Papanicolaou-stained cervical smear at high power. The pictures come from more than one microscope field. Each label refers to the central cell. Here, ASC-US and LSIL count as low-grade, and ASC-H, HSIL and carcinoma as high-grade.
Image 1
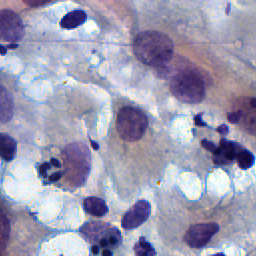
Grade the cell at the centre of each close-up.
Seen here: negative (NILM).
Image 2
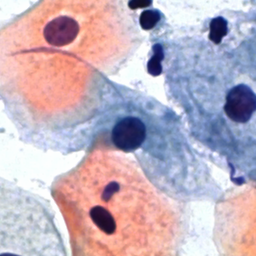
Read as negative (NILM).
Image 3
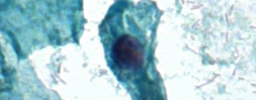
Classified as negative (NILM).
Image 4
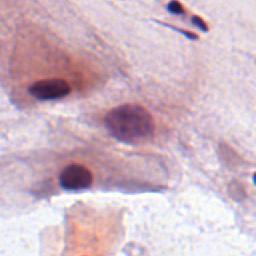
Interpretation: negative (NILM).
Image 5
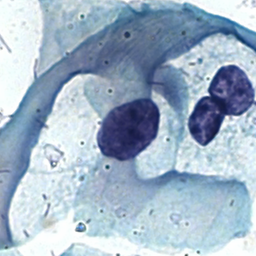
Seen here: low-grade.
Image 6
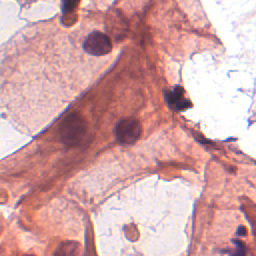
Seen here: negative (NILM).
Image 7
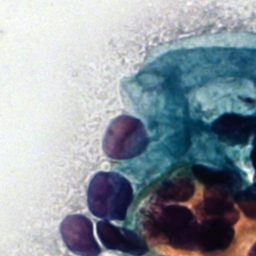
Seen here: high-grade squamous abnormality (ASC-H, HSIL or carcinoma).
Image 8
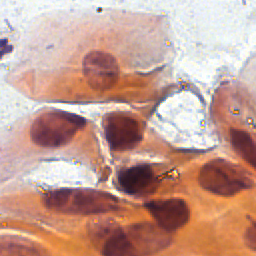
Seen here: low-grade.